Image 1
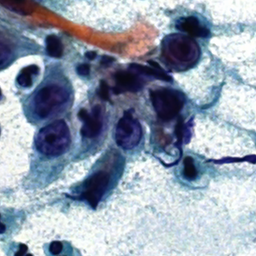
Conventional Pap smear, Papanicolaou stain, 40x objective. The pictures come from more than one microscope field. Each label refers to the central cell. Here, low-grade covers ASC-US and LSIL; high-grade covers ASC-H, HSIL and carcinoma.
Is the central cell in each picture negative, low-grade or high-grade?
Interpretation: high-grade (ASC-H or worse).
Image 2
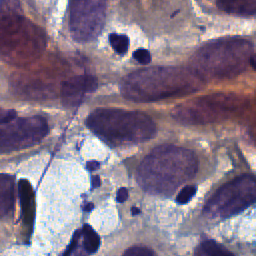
Seen here: high-grade (ASC-H or worse).
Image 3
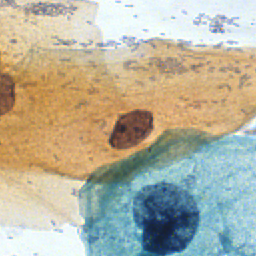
Seen here: negative for intraepithelial lesion or malignancy (NILM).